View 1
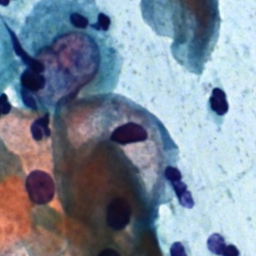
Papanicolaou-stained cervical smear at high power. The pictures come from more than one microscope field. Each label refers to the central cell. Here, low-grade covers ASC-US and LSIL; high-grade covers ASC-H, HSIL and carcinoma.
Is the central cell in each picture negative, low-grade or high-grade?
NILM.
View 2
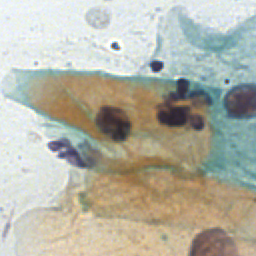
Seen here: NILM.
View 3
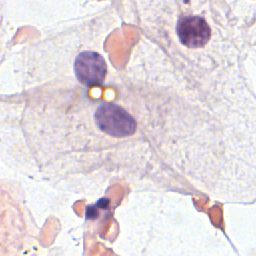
NILM.
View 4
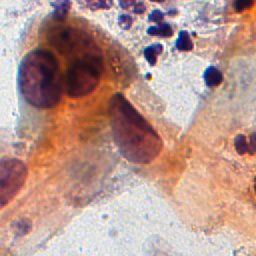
Low-grade (ASC-US or LSIL).
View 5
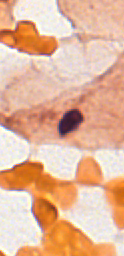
Seen here: NILM.
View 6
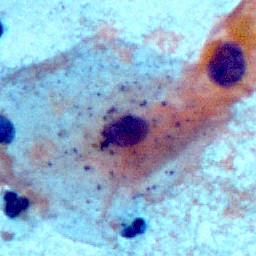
Interpretation: NILM.
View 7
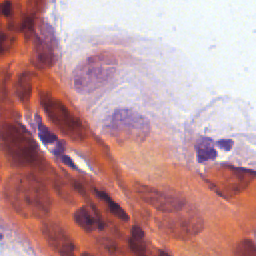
Classified as low-grade (ASC-US or LSIL).
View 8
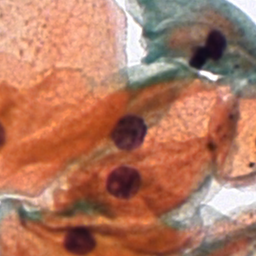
NILM.